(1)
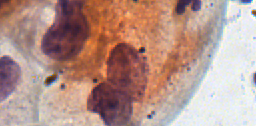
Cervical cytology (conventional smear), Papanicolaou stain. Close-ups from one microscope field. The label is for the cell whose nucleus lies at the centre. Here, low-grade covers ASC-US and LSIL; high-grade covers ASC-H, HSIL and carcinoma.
Read as low-grade range, ASC-US to LSIL.
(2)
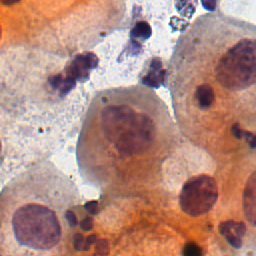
Interpretation: low-grade range, ASC-US to LSIL.
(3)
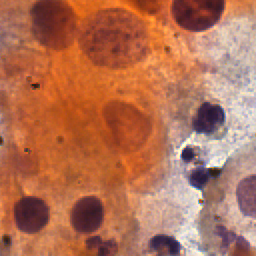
Low-grade range, ASC-US to LSIL.
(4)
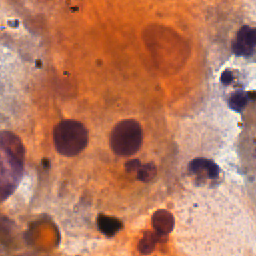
Seen here: negative (NILM).
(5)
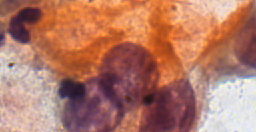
Classified as low-grade range, ASC-US to LSIL.